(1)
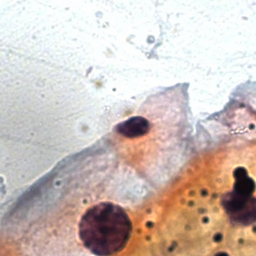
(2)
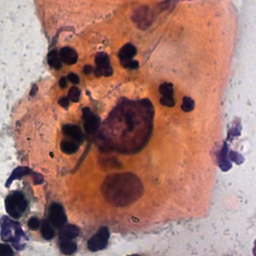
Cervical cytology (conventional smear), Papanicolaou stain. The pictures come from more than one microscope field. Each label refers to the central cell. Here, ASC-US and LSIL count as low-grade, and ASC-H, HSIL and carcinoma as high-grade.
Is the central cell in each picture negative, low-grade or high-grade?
Image 1: negative for intraepithelial lesion or malignancy (NILM)
Image 2: atypical or low-grade squamous change (ASC-US or LSIL)